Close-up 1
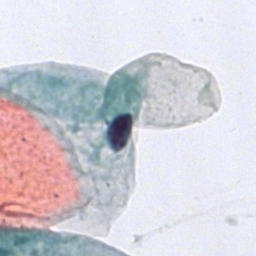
Papanicolaou-stained cervical smear at high power.
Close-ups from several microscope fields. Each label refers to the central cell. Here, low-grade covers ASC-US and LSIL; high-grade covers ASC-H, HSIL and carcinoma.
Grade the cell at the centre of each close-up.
Negative (NILM).
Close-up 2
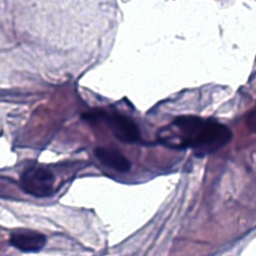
Read as negative (NILM).
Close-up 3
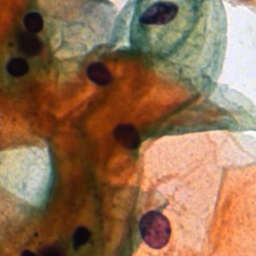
Interpretation: negative (NILM).
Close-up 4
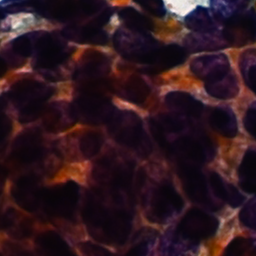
Read as high-grade.
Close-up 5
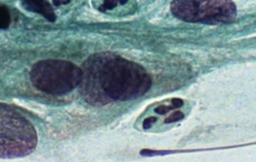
Seen here: low-grade (ASC-US or LSIL).